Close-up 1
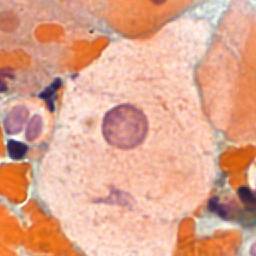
Papanicolaou-stained cervical smear at high power.
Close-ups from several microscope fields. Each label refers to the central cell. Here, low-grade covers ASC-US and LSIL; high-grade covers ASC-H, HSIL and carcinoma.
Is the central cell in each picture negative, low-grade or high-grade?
Interpretation: negative for intraepithelial lesion or malignancy (NILM).
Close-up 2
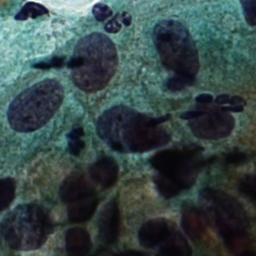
High-grade squamous abnormality (ASC-H, HSIL or carcinoma).
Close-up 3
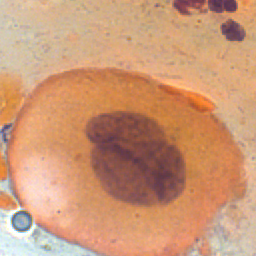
Interpretation: low-grade range, ASC-US to LSIL.
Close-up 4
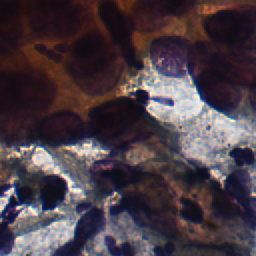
Read as high-grade squamous abnormality (ASC-H, HSIL or carcinoma).
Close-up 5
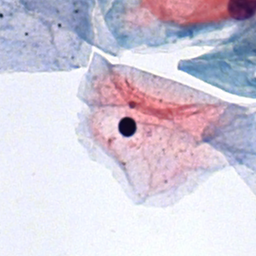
Interpretation: negative for intraepithelial lesion or malignancy (NILM).
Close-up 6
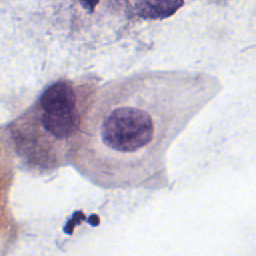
Seen here: negative for intraepithelial lesion or malignancy (NILM).
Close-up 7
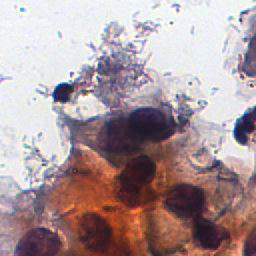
Classified as low-grade range, ASC-US to LSIL.
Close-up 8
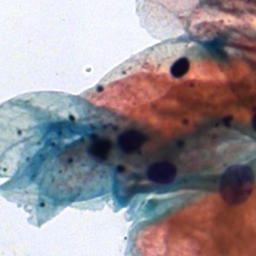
Classified as negative for intraepithelial lesion or malignancy (NILM).